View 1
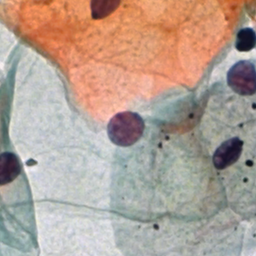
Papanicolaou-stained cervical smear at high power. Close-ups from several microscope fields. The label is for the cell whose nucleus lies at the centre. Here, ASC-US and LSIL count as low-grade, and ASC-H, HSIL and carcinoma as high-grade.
Grade: negative (NILM)
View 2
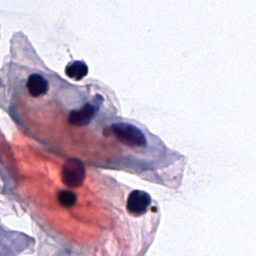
Grade: negative (NILM)